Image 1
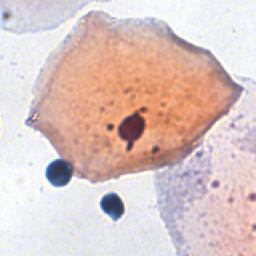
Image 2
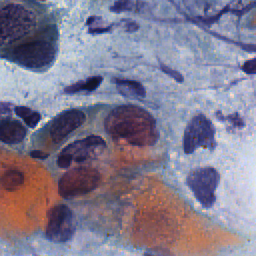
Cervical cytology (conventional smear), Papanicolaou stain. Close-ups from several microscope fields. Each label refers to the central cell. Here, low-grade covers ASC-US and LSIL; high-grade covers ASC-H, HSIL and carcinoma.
Image 1: negative for intraepithelial lesion or malignancy (NILM)
Image 2: high-grade range, ASC-H to squamous cell carcinoma